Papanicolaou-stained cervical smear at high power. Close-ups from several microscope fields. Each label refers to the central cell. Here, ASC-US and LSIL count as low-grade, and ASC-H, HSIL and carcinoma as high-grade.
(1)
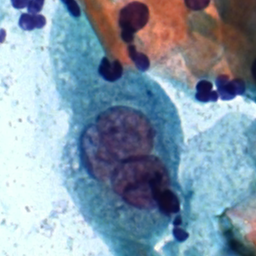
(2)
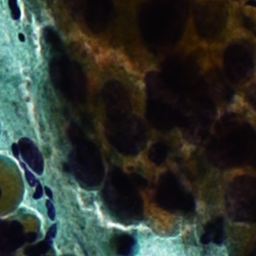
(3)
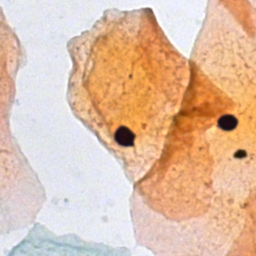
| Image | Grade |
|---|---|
| 1 | atypical or low-grade squamous change (ASC-US or LSIL) |
| 2 | high-grade |
| 3 | negative for intraepithelial lesion or malignancy (NILM) |